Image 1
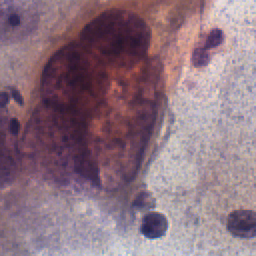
Conventional Pap smear, Papanicolaou stain, 40x objective.
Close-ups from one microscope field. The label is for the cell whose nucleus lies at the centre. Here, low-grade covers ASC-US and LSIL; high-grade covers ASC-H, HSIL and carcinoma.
Interpretation: low-grade.
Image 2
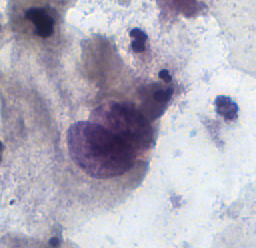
Interpretation: low-grade.
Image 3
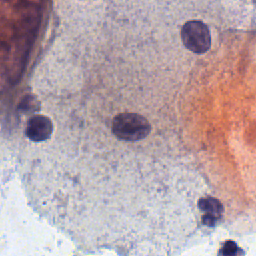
Seen here: negative for intraepithelial lesion or malignancy (NILM).
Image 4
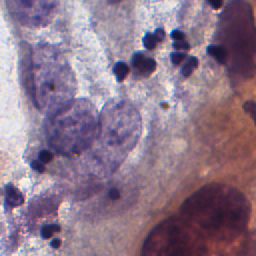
Low-grade.
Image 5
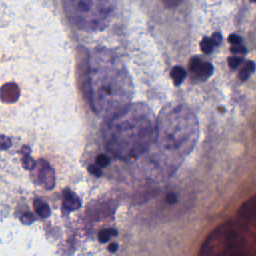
Classified as low-grade.
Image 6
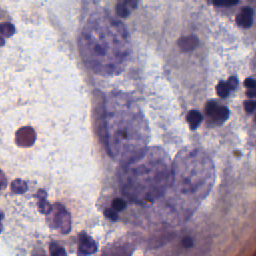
Classified as low-grade.
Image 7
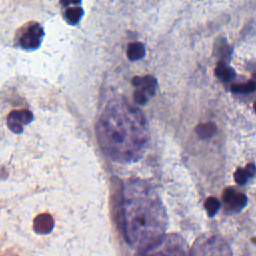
Classified as low-grade.
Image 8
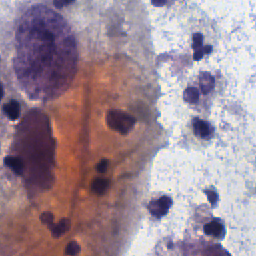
Seen here: negative for intraepithelial lesion or malignancy (NILM).